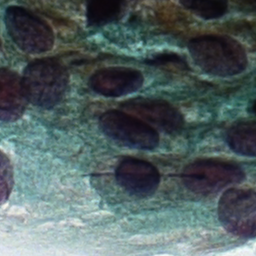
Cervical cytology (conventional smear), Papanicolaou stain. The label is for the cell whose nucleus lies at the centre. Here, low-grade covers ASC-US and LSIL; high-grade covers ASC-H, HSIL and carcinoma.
Seen here: high-grade (ASC-H or worse).